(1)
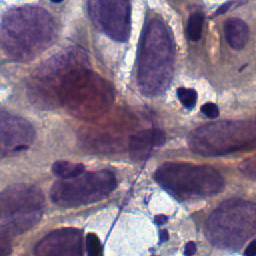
Pap test, conventional preparation, light microscopy.
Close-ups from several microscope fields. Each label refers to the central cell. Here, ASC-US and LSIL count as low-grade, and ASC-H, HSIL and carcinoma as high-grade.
Grade: high-grade
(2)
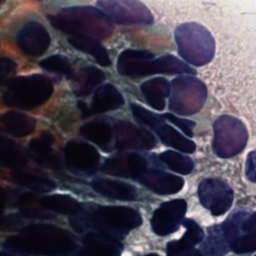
Grade: high-grade
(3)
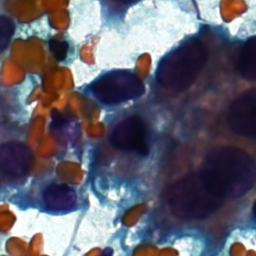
Grade: high-grade
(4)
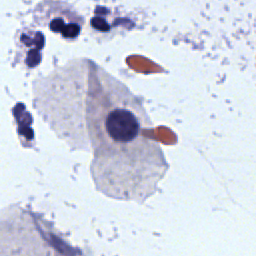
Grade: negative for intraepithelial lesion or malignancy (NILM)
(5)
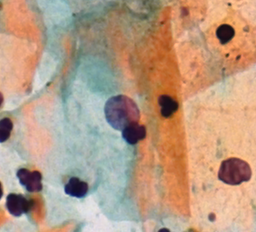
Grade: negative for intraepithelial lesion or malignancy (NILM)
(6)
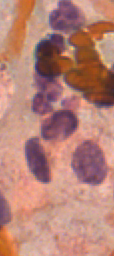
Grade: negative for intraepithelial lesion or malignancy (NILM)
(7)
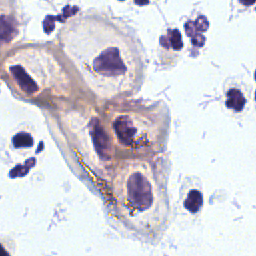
Grade: atypical or low-grade squamous change (ASC-US or LSIL)
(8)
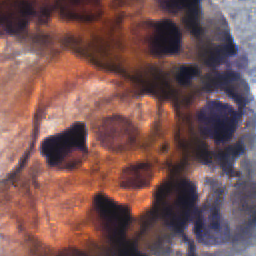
Grade: atypical or low-grade squamous change (ASC-US or LSIL)